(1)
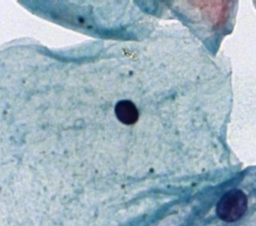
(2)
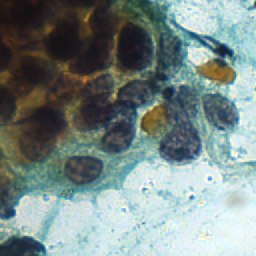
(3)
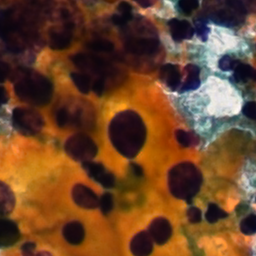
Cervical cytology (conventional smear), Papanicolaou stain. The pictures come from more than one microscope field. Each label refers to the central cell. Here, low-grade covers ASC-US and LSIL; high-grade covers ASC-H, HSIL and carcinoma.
{"image_1": "NILM", "image_2": "high-grade", "image_3": "low-grade"}